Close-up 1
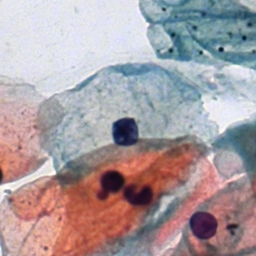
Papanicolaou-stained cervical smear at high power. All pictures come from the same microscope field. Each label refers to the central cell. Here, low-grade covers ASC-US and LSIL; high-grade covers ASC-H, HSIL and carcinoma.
NILM.
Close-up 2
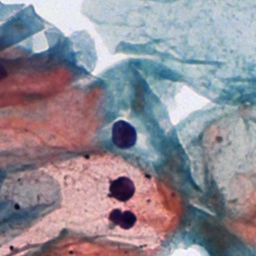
Read as NILM.